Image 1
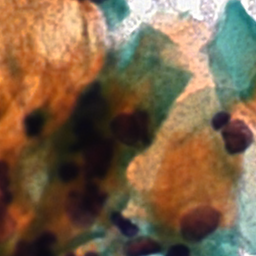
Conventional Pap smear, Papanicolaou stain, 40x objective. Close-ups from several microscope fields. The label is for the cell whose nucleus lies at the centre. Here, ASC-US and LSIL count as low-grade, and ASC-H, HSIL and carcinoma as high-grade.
Grade: negative (NILM)
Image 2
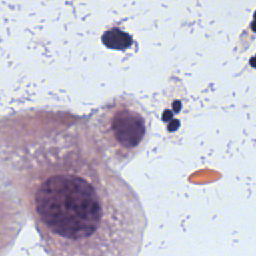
Grade: negative (NILM)
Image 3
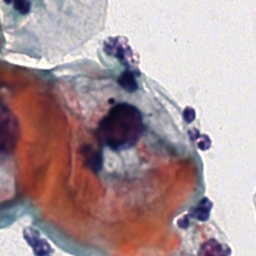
Grade: low-grade
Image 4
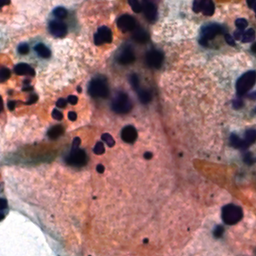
Grade: negative (NILM)
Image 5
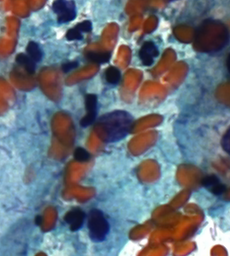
Grade: negative (NILM)